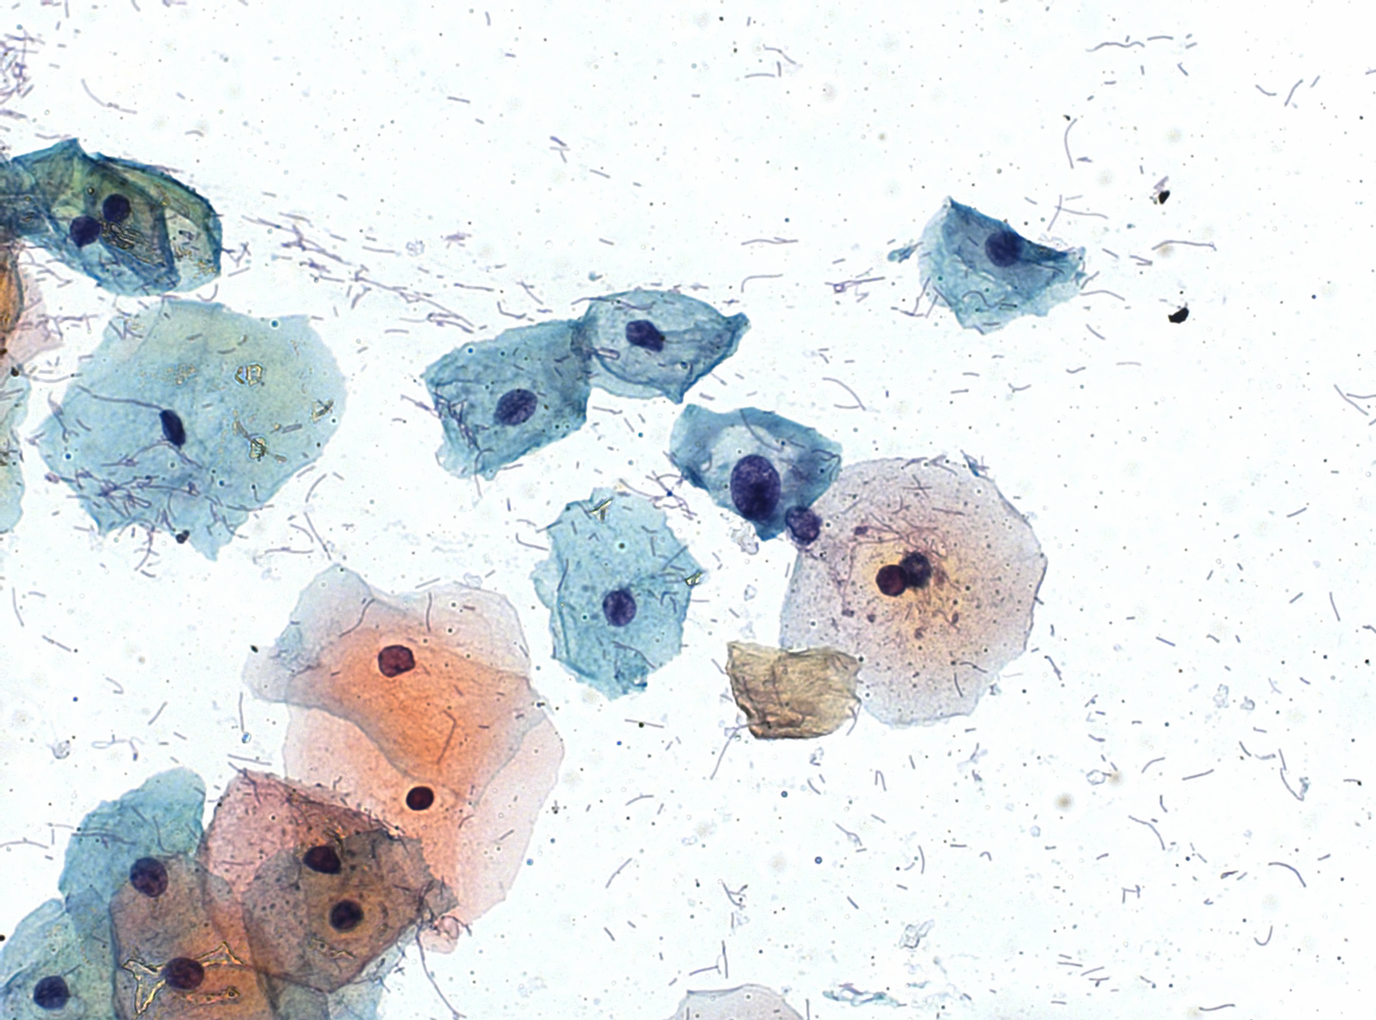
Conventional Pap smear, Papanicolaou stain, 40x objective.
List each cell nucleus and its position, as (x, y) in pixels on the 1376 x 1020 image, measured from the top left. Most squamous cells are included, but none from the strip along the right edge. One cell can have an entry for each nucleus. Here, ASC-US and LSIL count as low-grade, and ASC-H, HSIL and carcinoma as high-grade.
NILM at (115, 208)
NILM at (85, 233)
NILM at (1005, 247)
NILM at (647, 335)
NILM at (515, 405)
NILM at (172, 434)
Low-grade at (756, 493)
NILM at (912, 573)
NILM at (888, 581)
NILM at (622, 603)
NILM at (398, 664)
NILM at (417, 796)
NILM at (324, 855)
NILM at (152, 878)
NILM at (346, 915)
NILM at (183, 973)
NILM at (48, 990)
Listed nuclei by grade: 16 NILM and 1 low-grade.
Most severe finding listed: low-grade (ASC-US or LSIL).